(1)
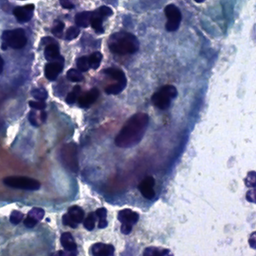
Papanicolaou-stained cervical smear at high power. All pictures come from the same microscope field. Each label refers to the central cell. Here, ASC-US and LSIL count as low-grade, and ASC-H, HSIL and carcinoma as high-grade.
Read as negative for intraepithelial lesion or malignancy (NILM).
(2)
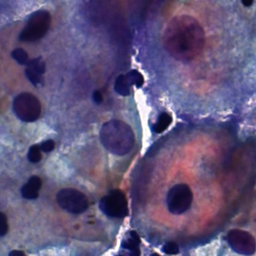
Seen here: negative for intraepithelial lesion or malignancy (NILM).
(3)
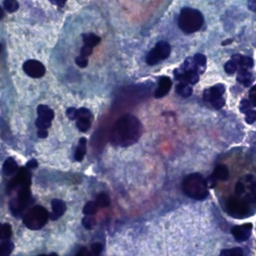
Seen here: negative for intraepithelial lesion or malignancy (NILM).
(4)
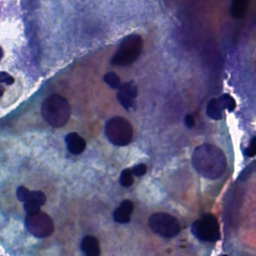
Read as negative for intraepithelial lesion or malignancy (NILM).
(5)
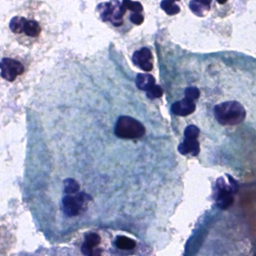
Read as negative for intraepithelial lesion or malignancy (NILM).
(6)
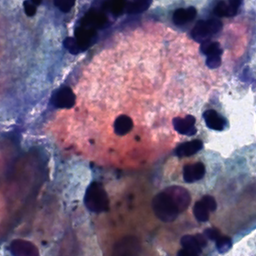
Read as negative for intraepithelial lesion or malignancy (NILM).